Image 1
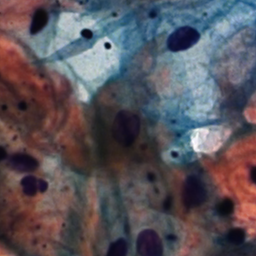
Papanicolaou-stained cervical smear at high power.
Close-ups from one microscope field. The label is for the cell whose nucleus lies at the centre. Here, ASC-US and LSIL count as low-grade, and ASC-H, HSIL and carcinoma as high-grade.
Negative (NILM).
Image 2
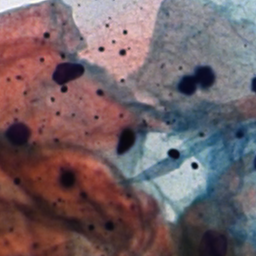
Seen here: negative (NILM).
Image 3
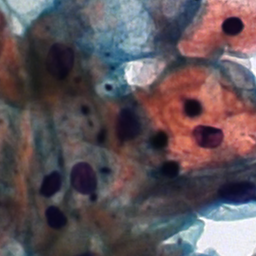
Negative (NILM).
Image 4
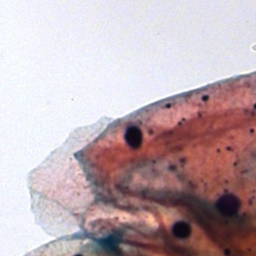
Seen here: negative (NILM).
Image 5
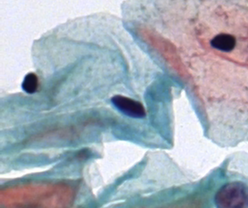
Seen here: negative (NILM).
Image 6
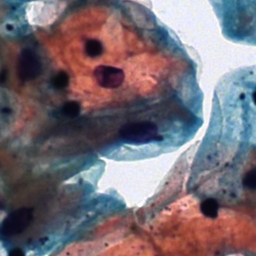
Seen here: negative (NILM).
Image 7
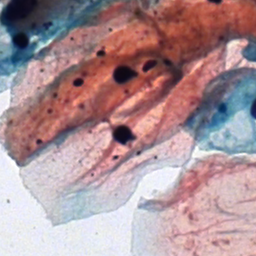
Negative (NILM).
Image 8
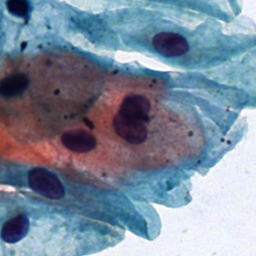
Classified as negative (NILM).